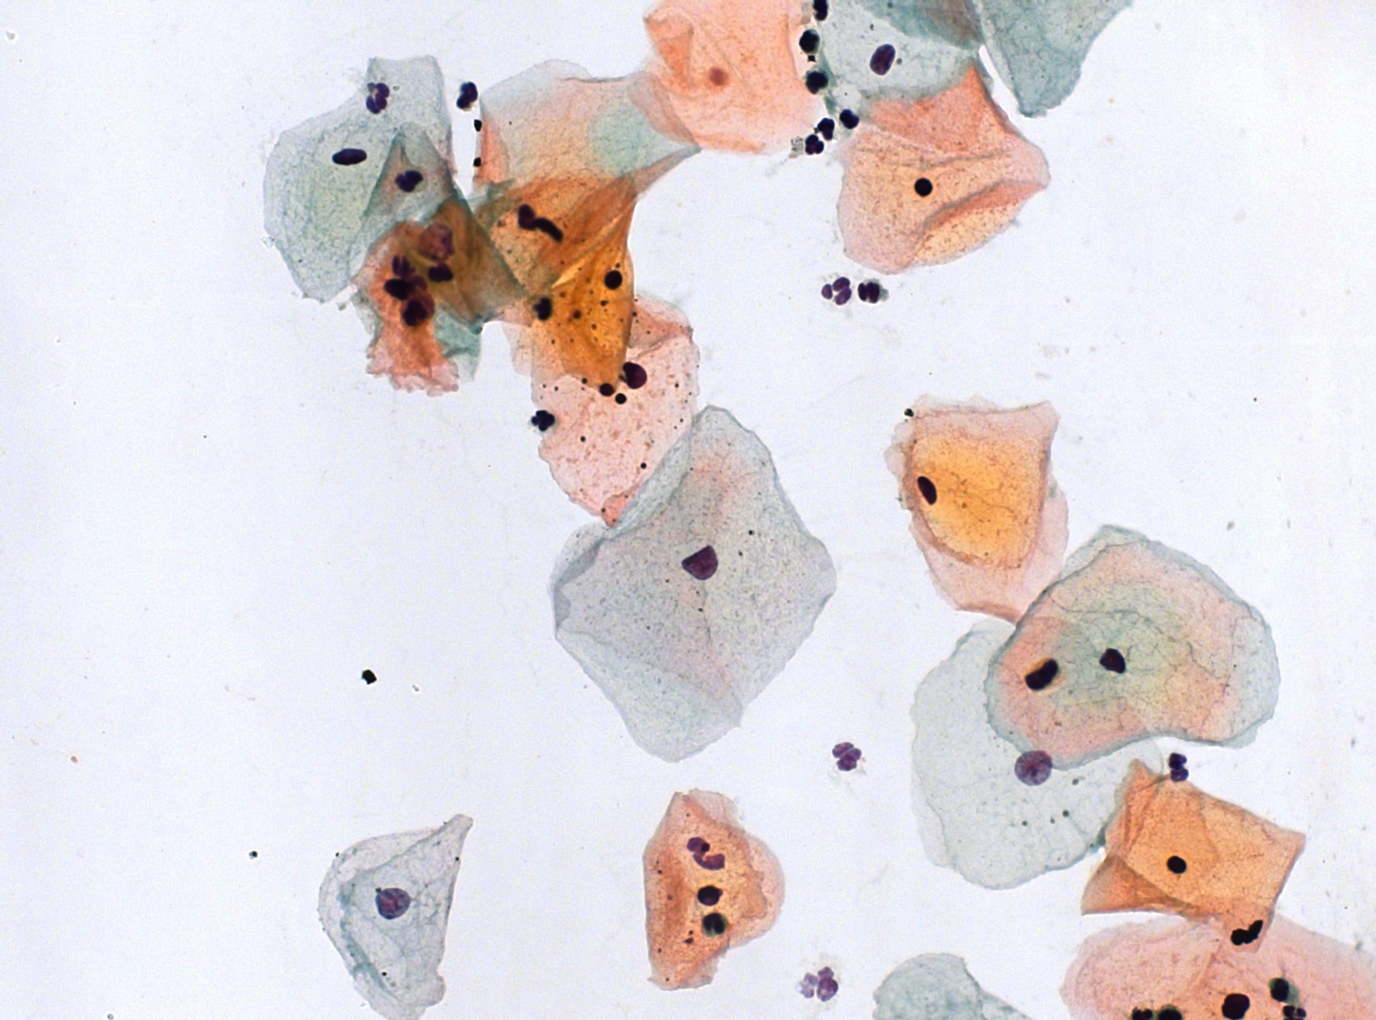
Cervical cytology (conventional smear), Papanicolaou stain.
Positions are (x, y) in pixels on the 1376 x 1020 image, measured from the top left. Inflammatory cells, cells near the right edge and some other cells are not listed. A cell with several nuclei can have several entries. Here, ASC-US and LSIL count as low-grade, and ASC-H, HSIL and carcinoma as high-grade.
NILM at (885, 59)
NILM at (354, 155)
NILM at (927, 187)
NILM at (528, 216)
NILM at (440, 241)
NILM at (616, 280)
NILM at (639, 372)
NILM at (931, 489)
NILM at (705, 564)
NILM at (1112, 657)
NILM at (1036, 765)
NILM at (1183, 871)
NILM at (713, 896)
NILM at (395, 903)
NILM at (1235, 1006)
Most severe finding listed: NILM.